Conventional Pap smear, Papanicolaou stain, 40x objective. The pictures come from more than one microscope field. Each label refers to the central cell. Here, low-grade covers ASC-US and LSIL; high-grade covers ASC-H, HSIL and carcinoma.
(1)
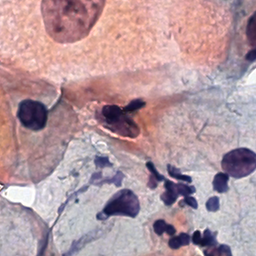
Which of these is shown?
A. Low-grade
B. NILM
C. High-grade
B. NILM
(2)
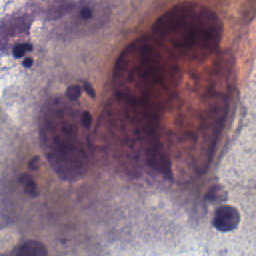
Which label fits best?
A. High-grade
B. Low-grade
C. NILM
B. Low-grade
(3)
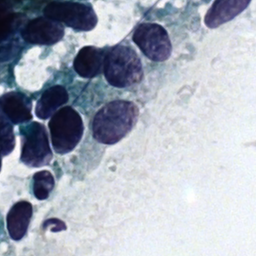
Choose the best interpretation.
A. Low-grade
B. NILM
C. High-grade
C. High-grade